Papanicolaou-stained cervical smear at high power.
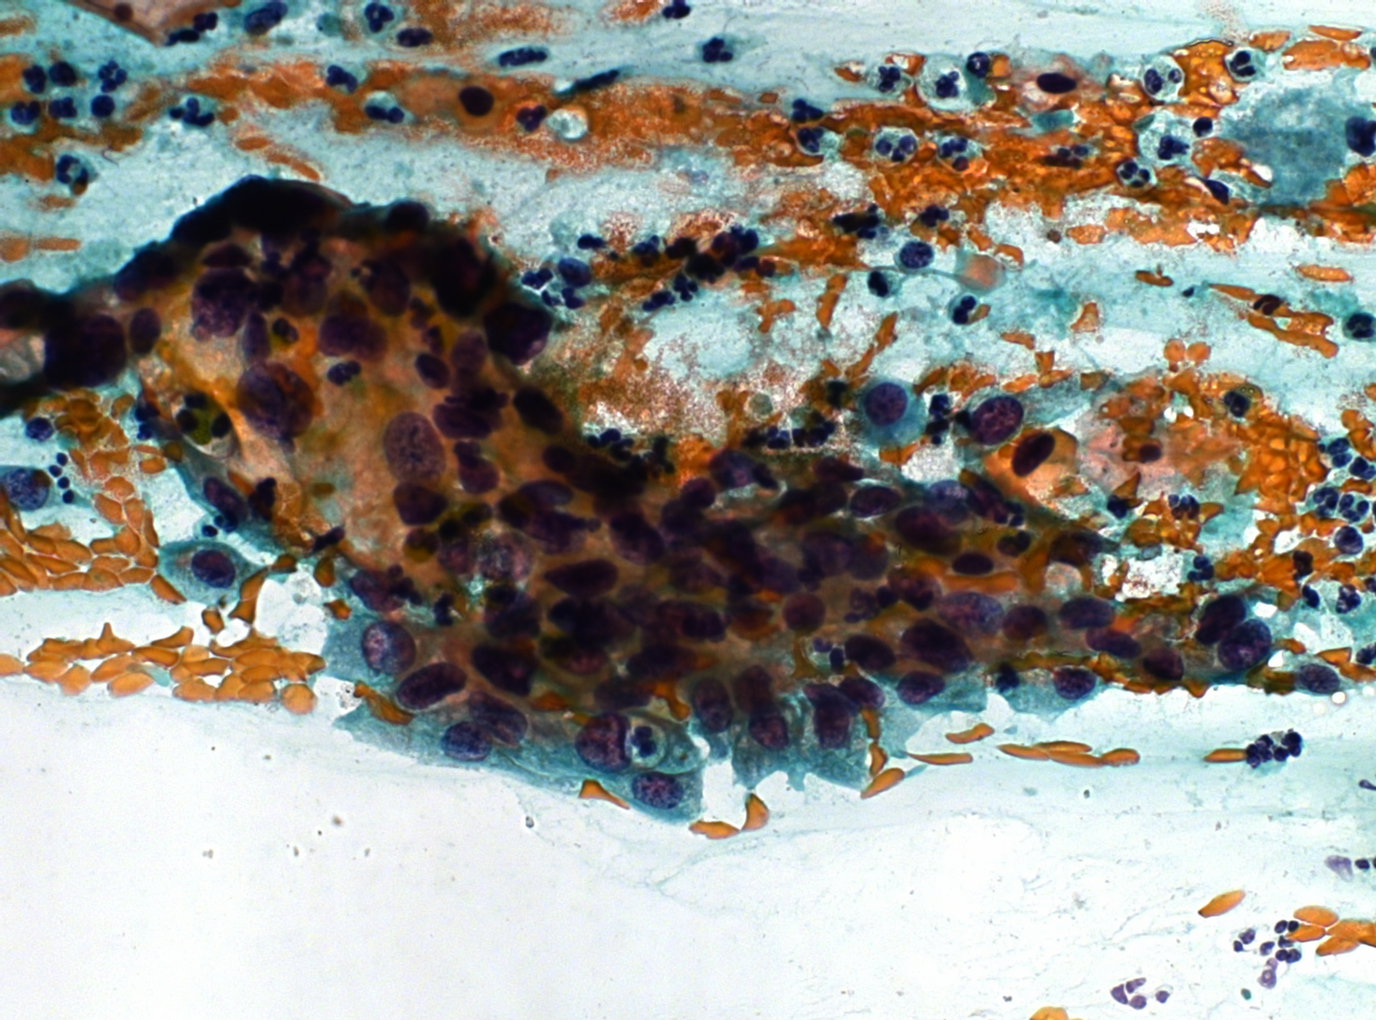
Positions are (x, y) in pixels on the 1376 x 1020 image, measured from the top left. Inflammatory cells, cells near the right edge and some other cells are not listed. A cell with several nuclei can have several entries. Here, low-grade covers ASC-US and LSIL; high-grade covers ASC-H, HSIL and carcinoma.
High-grade at (401, 215)
High-grade at (227, 252)
High-grade at (132, 279)
High-grade at (387, 282)
High-grade at (456, 290)
High-grade at (305, 296)
High-grade at (219, 305)
High-grade at (341, 329)
High-grade at (147, 330)
High-grade at (522, 336)
High-grade at (86, 350)
High-grade at (467, 353)
High-grade at (432, 371)
High-grade at (278, 398)
High-grade at (891, 404)
High-grade at (531, 410)
High-grade at (452, 417)
High-grade at (989, 424)
High-grade at (417, 450)
High-grade at (1034, 451)
High-grade at (476, 467)
High-grade at (836, 467)
High-grade at (731, 469)
High-grade at (596, 472)
High-grade at (19, 487)
High-grade at (546, 491)
High-grade at (819, 493)
High-grade at (884, 496)
High-grade at (941, 497)
High-grade at (984, 497)
High-grade at (420, 502)
High-grade at (231, 505)
High-grade at (683, 508)
High-grade at (545, 521)
High-grade at (636, 538)
High-grade at (728, 547)
High-grade at (462, 548)
High-grade at (824, 550)
High-grade at (509, 557)
High-grade at (869, 566)
High-grade at (215, 568)
High-grade at (584, 569)
High-grade at (774, 569)
High-grade at (693, 580)
High-grade at (374, 586)
High-grade at (920, 586)
High-grade at (510, 602)
High-grade at (638, 610)
High-grade at (801, 610)
High-grade at (753, 611)
High-grade at (966, 611)
High-grade at (1217, 616)
High-grade at (1079, 617)
High-grade at (690, 619)
High-grade at (1037, 620)
High-grade at (1119, 643)
High-grade at (393, 646)
High-grade at (933, 647)
High-grade at (581, 649)
High-grade at (878, 650)
High-grade at (1247, 650)
High-grade at (663, 658)
High-grade at (504, 668)
High-grade at (1079, 680)
High-grade at (924, 682)
High-grade at (431, 686)
High-grade at (762, 688)
High-grade at (860, 688)
High-grade at (620, 700)
High-grade at (707, 704)
High-grade at (497, 712)
High-grade at (830, 721)
High-grade at (774, 731)
High-grade at (474, 733)
High-grade at (605, 742)
High-grade at (660, 797)
Listed nuclei by grade: 76 high-grade.
Highest grade among these cells: high-grade squamous abnormality (ASC-H, HSIL or carcinoma).